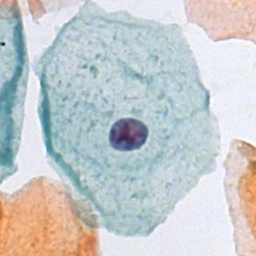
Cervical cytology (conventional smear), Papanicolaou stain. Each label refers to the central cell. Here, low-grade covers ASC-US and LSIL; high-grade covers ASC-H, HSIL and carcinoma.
Grade: NILM